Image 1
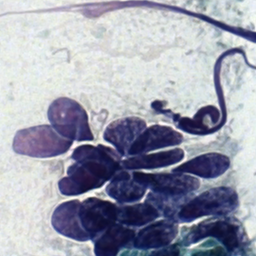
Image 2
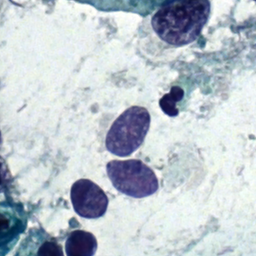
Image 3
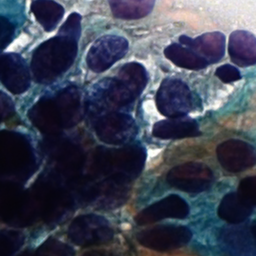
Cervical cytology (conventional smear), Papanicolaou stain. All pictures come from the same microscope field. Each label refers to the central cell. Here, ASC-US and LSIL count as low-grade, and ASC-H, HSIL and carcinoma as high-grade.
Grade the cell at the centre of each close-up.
Image 1: high-grade range, ASC-H to squamous cell carcinoma
Image 2: high-grade range, ASC-H to squamous cell carcinoma
Image 3: high-grade range, ASC-H to squamous cell carcinoma